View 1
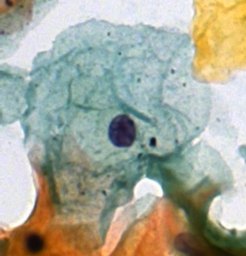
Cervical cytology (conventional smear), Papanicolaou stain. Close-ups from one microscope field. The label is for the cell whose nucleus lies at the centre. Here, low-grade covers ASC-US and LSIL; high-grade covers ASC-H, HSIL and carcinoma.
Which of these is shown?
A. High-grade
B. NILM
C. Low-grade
B. NILM
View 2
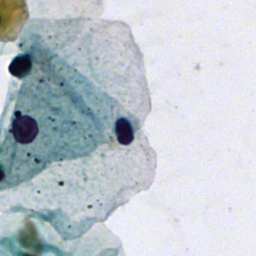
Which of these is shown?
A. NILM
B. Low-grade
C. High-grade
A. NILM